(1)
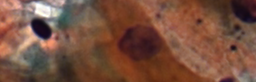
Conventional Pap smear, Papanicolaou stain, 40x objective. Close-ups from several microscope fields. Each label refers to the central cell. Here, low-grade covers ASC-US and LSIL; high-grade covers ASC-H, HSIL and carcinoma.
{"grade": "NILM"}
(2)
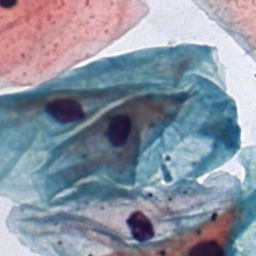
{"grade": "NILM"}
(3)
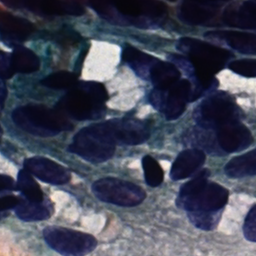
{"grade": "high-grade"}
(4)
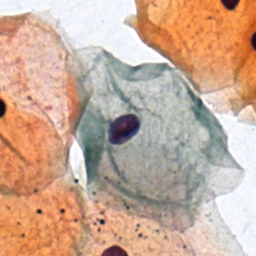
{"grade": "NILM"}
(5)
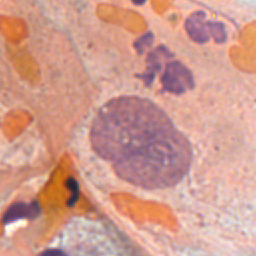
{"grade": "low-grade"}